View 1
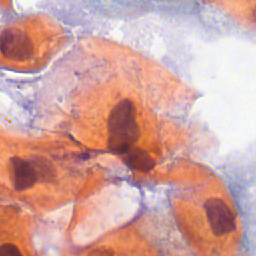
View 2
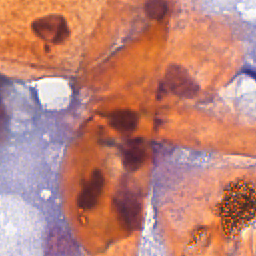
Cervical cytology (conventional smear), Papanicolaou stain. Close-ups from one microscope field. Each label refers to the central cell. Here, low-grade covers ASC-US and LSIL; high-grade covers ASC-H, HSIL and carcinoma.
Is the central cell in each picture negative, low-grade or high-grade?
View 1: negative (NILM)
View 2: negative (NILM)